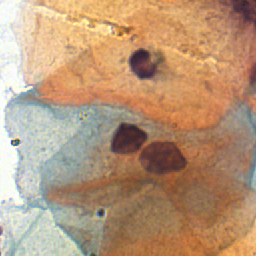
Papanicolaou-stained cervical smear at high power.
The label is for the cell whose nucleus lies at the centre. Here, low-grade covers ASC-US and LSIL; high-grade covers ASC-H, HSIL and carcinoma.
{"grade": "NILM"}